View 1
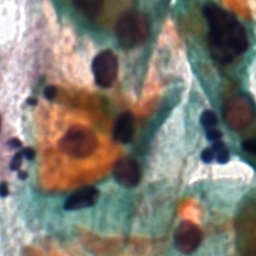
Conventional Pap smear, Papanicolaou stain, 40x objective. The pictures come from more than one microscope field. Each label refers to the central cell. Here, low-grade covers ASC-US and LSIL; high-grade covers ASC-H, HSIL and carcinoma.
Classified as negative (NILM).
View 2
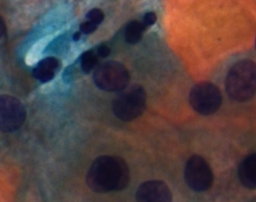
Classified as negative (NILM).
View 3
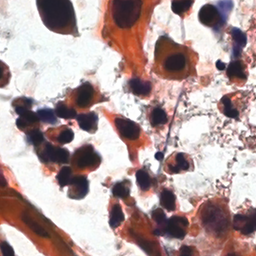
Read as high-grade range, ASC-H to squamous cell carcinoma.
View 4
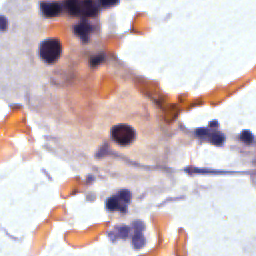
Negative (NILM).
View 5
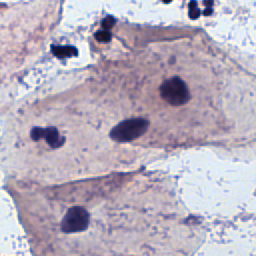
Seen here: negative (NILM).
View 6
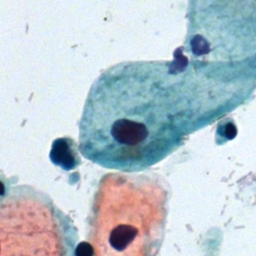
Read as negative (NILM).